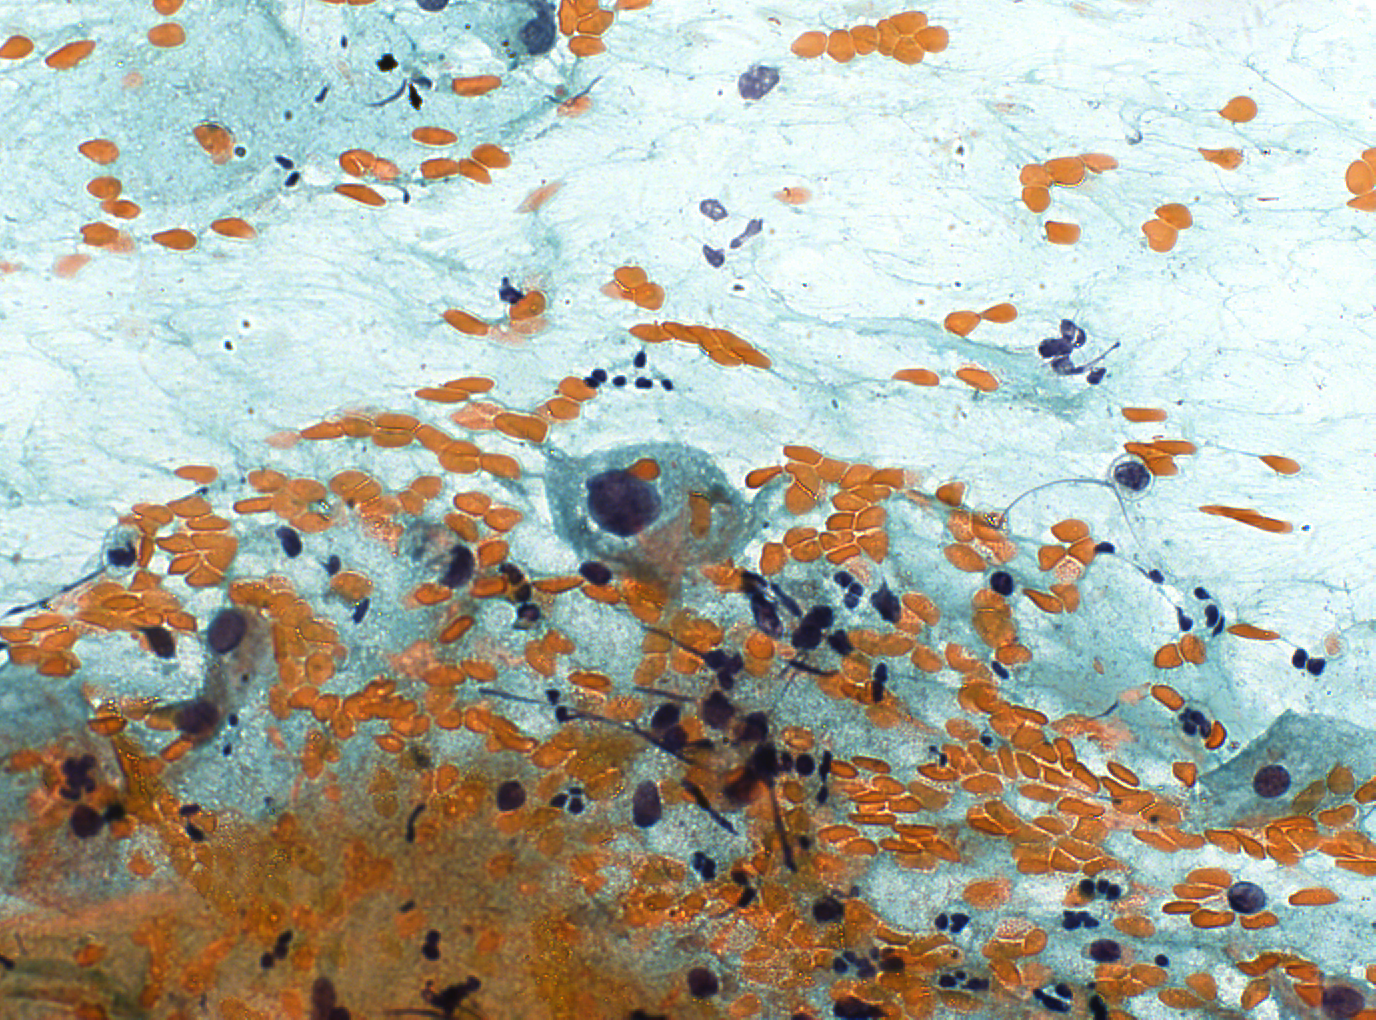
Cervical cytology (conventional smear), Papanicolaou stain.
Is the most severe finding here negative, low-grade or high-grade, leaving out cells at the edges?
Low-grade (ASC-US or LSIL).
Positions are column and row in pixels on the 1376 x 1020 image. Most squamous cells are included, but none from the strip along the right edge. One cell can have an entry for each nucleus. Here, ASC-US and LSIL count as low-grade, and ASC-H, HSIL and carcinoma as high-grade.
Low-grade: column 625, row 505
Negative for intraepithelial lesion or malignancy (NILM): column 223, row 637; column 193, row 721; column 88, row 818